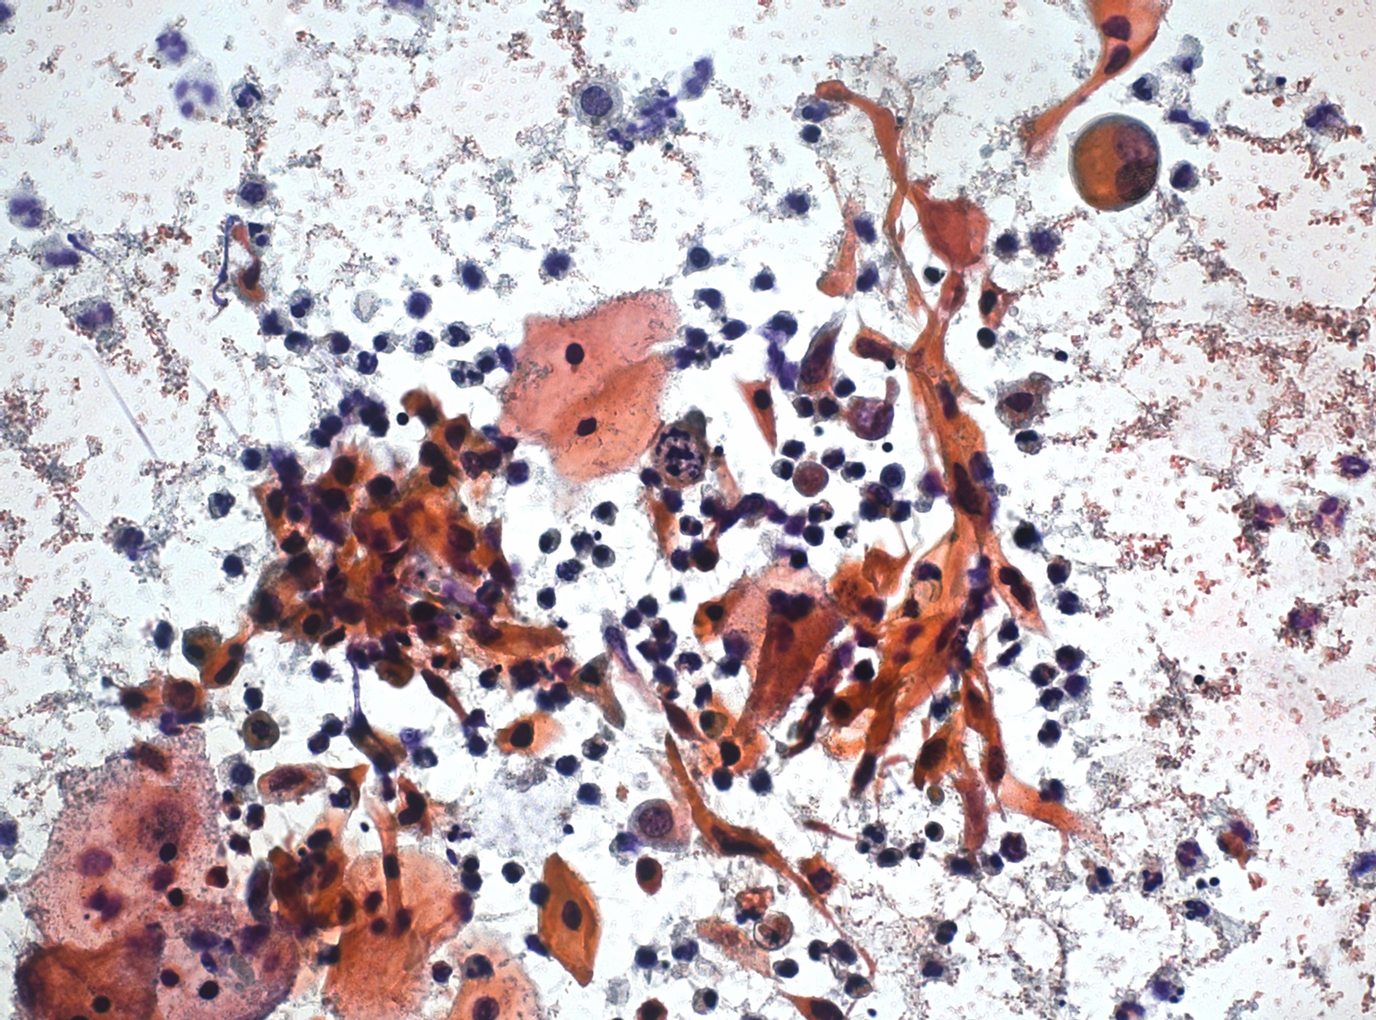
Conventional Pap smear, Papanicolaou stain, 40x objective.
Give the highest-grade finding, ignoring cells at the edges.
High-grade (ASC-H or worse).
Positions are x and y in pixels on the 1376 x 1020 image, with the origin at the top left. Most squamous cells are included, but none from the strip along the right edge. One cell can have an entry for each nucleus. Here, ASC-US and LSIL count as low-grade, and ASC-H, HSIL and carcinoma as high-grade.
High-grade (ASC-H or worse): x=877, y=346; x=818, y=363; x=456, y=439; x=492, y=459; x=468, y=463; x=348, y=467; x=442, y=478; x=271, y=494; x=966, y=495; x=751, y=505; x=293, y=537; x=1012, y=574; x=1024, y=591; x=272, y=606; x=947, y=633; x=616, y=642; x=439, y=683; x=182, y=694; x=980, y=707; x=682, y=719; x=937, y=752; x=866, y=765; x=991, y=767; x=288, y=776; x=416, y=805; x=412, y=817; x=734, y=844; x=391, y=865; x=820, y=884; x=262, y=889
Low-grade: x=1118, y=31; x=1113, y=56; x=1135, y=139; x=1136, y=180; x=1019, y=402; x=461, y=539
Negative (NILM): x=578, y=354; x=588, y=425; x=528, y=734; x=170, y=847; x=98, y=861; x=573, y=917; x=210, y=989; x=102, y=1000
Listed nuclei by grade: 30 high-grade, 8 NILM and 6 low-grade.